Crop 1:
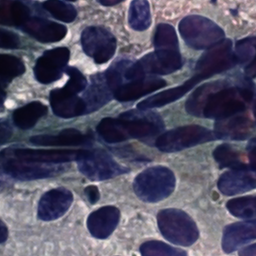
Cervical cytology (conventional smear), Papanicolaou stain.
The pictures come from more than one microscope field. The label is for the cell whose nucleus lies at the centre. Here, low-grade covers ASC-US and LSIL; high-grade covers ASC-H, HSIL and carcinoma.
Interpretation: high-grade squamous abnormality (ASC-H, HSIL or carcinoma).
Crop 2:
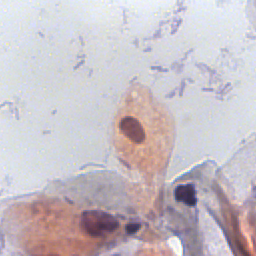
Read as negative (NILM).
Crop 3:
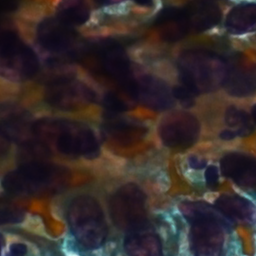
Classified as high-grade squamous abnormality (ASC-H, HSIL or carcinoma).
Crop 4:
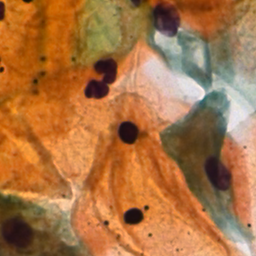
Seen here: negative (NILM).
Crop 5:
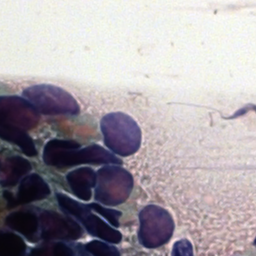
High-grade squamous abnormality (ASC-H, HSIL or carcinoma).
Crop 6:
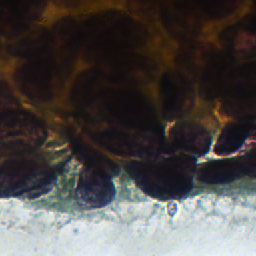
Interpretation: high-grade squamous abnormality (ASC-H, HSIL or carcinoma).